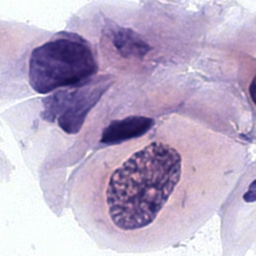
Pap test, conventional preparation, light microscopy.
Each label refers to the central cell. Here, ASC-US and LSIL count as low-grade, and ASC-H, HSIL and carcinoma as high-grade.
Grade: low-grade (ASC-US or LSIL)